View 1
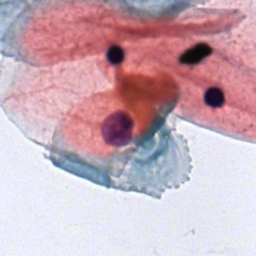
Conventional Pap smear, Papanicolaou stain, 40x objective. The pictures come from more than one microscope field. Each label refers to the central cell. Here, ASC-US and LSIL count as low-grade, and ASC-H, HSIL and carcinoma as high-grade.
{"grade": "NILM"}
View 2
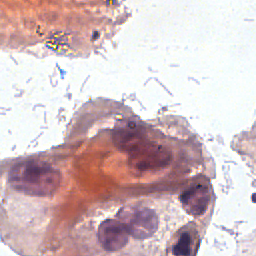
{"grade": "low-grade"}